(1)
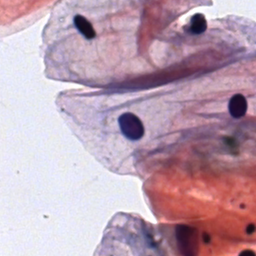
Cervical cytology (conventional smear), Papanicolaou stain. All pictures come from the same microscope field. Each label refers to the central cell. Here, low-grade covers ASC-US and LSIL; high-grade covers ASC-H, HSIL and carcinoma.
Classified as negative for intraepithelial lesion or malignancy (NILM).
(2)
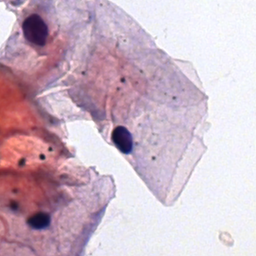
Seen here: negative for intraepithelial lesion or malignancy (NILM).
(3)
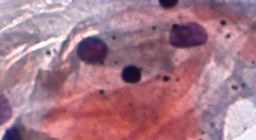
Classified as negative for intraepithelial lesion or malignancy (NILM).
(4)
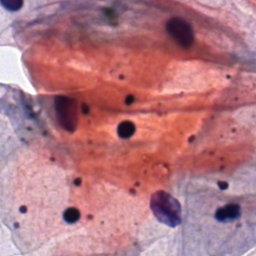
Negative for intraepithelial lesion or malignancy (NILM).
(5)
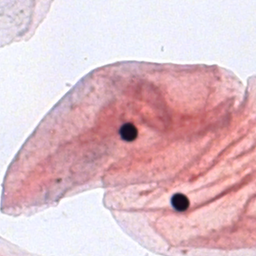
Classified as negative for intraepithelial lesion or malignancy (NILM).
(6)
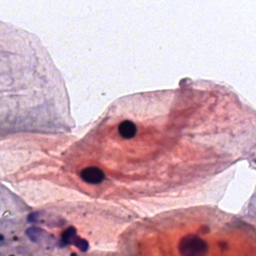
Interpretation: negative for intraepithelial lesion or malignancy (NILM).